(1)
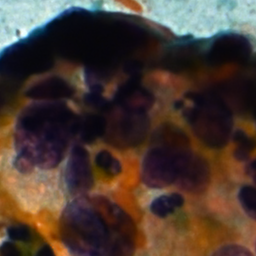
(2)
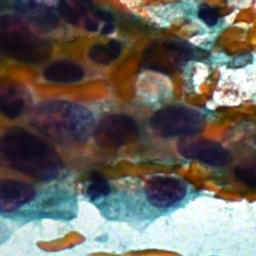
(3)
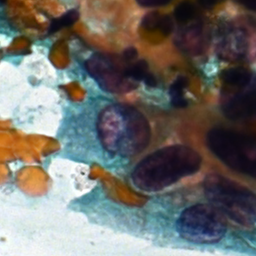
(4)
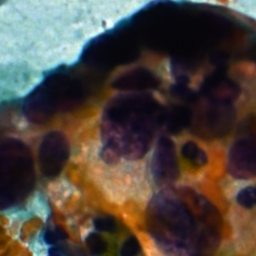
Papanicolaou-stained cervical smear at high power.
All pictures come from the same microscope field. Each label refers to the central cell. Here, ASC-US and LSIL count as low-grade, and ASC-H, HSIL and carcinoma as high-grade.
Image 1: high-grade (ASC-H or worse)
Image 2: high-grade (ASC-H or worse)
Image 3: high-grade (ASC-H or worse)
Image 4: high-grade (ASC-H or worse)